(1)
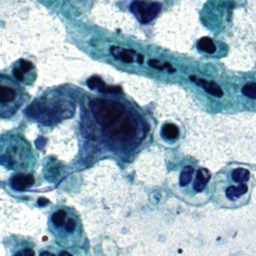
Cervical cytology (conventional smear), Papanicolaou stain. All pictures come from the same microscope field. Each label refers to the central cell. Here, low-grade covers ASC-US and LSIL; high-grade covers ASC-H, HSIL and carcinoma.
Classified as high-grade.
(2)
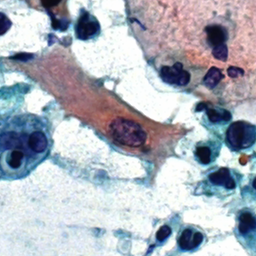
Read as low-grade (ASC-US or LSIL).
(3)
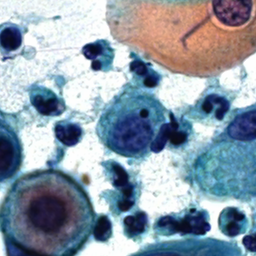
Seen here: high-grade.
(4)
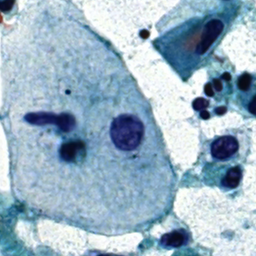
Interpretation: low-grade (ASC-US or LSIL).
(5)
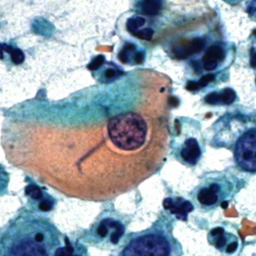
Interpretation: low-grade (ASC-US or LSIL).